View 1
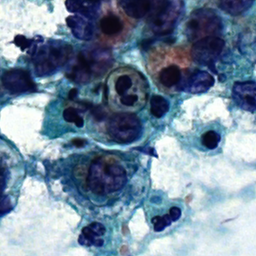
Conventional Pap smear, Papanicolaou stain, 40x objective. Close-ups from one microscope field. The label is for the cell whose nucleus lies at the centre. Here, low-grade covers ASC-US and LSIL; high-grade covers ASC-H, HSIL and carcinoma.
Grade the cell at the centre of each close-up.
High-grade squamous abnormality (ASC-H, HSIL or carcinoma).
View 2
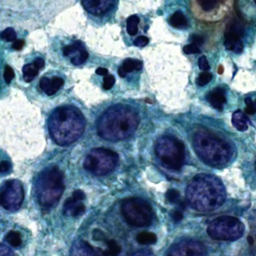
High-grade squamous abnormality (ASC-H, HSIL or carcinoma).
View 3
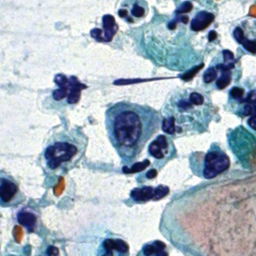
Read as high-grade squamous abnormality (ASC-H, HSIL or carcinoma).